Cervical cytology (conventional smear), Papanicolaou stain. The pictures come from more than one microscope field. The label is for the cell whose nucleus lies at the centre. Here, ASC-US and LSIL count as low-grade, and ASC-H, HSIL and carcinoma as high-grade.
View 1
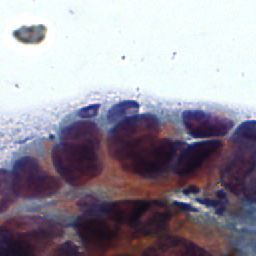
Interpretation: high-grade range, ASC-H to squamous cell carcinoma.
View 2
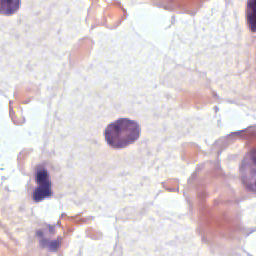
Classified as NILM.
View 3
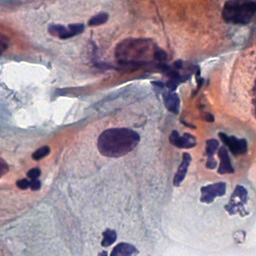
Read as NILM.